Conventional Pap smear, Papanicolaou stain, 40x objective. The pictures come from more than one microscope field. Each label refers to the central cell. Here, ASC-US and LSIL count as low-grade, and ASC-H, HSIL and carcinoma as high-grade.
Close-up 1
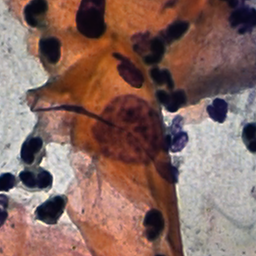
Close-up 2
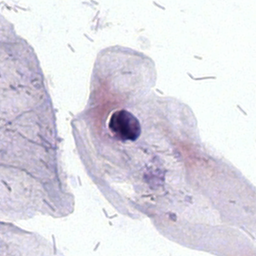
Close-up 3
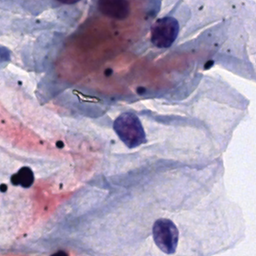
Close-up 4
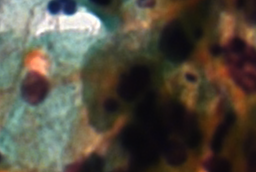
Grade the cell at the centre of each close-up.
Close-up 1: low-grade (ASC-US or LSIL)
Close-up 2: NILM
Close-up 3: NILM
Close-up 4: NILM